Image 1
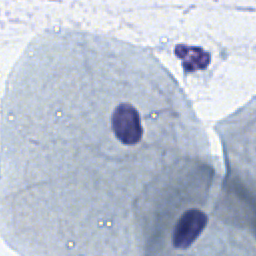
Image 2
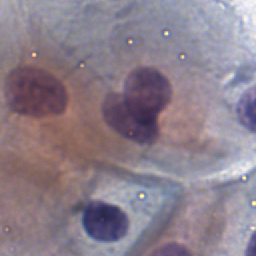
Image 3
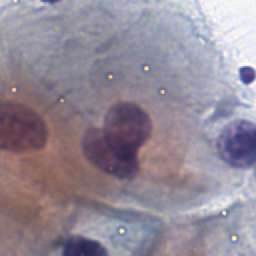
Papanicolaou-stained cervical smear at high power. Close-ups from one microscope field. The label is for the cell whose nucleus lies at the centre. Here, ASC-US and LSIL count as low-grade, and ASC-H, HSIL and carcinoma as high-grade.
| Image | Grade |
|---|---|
| 1 | NILM |
| 2 | low-grade (ASC-US or LSIL) |
| 3 | low-grade (ASC-US or LSIL) |